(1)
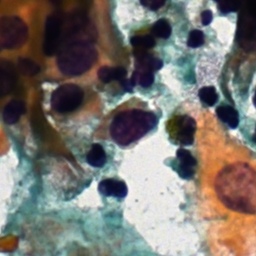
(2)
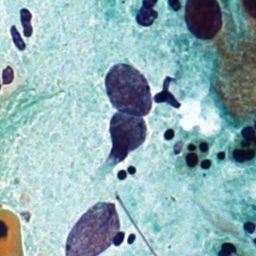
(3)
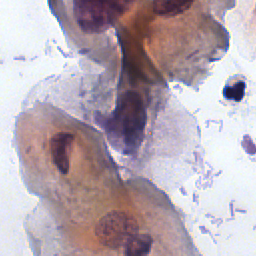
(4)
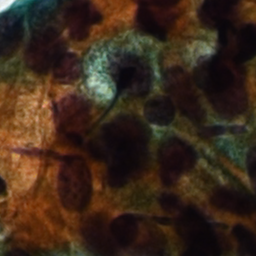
Cervical cytology (conventional smear), Papanicolaou stain.
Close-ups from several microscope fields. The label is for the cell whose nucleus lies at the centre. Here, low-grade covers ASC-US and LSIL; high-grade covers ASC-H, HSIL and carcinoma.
Image 1: high-grade range, ASC-H to squamous cell carcinoma
Image 2: high-grade range, ASC-H to squamous cell carcinoma
Image 3: low-grade range, ASC-US to LSIL
Image 4: high-grade range, ASC-H to squamous cell carcinoma